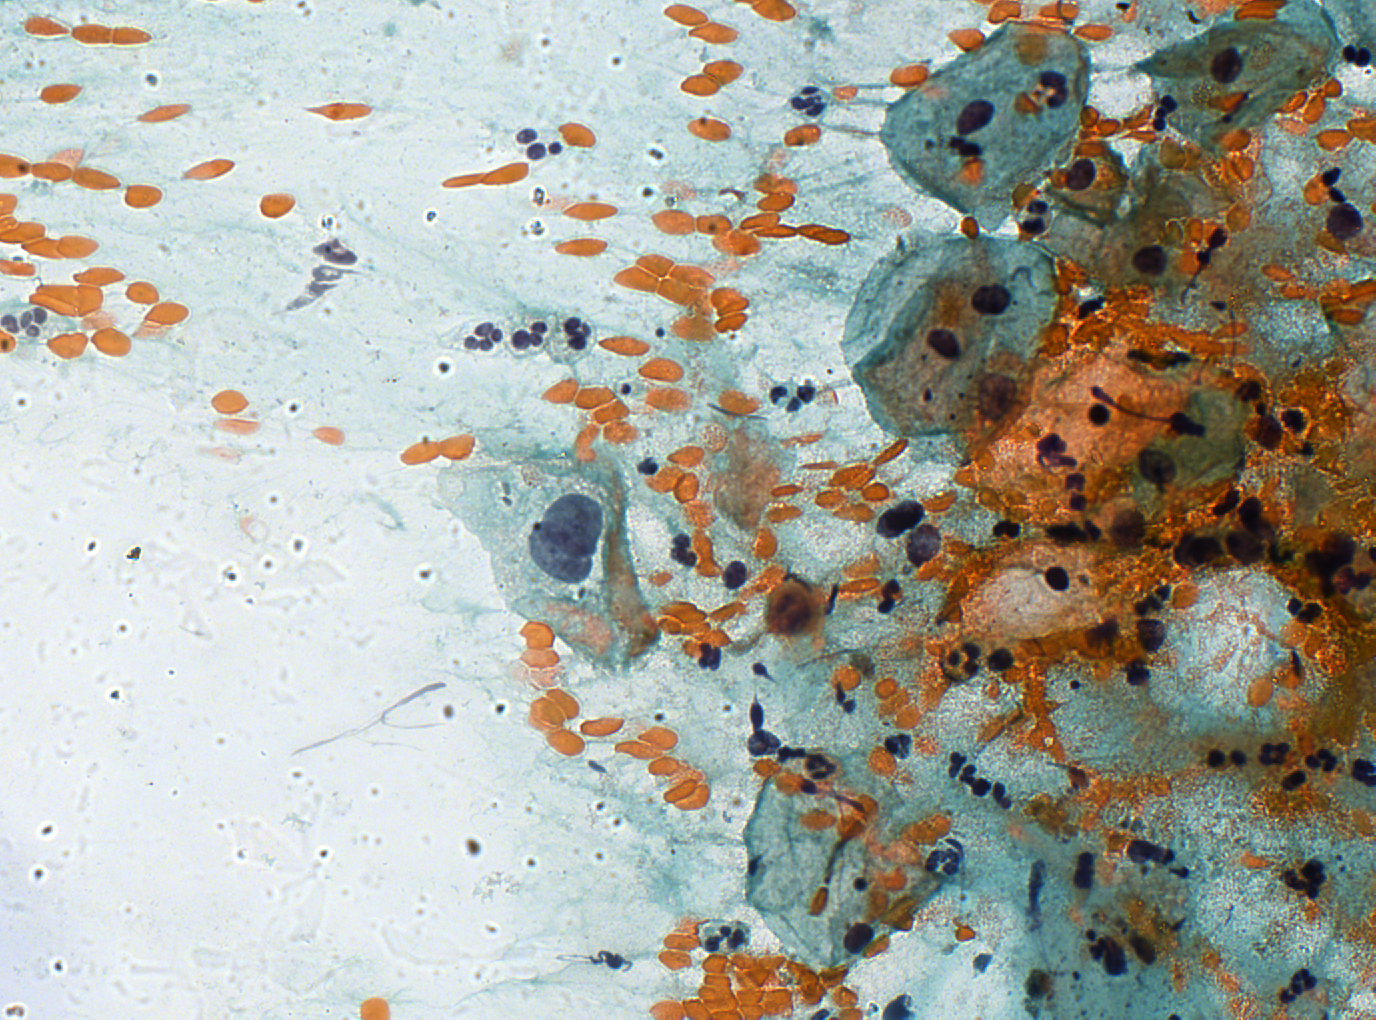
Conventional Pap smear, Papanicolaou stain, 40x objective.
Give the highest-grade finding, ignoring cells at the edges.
Low-grade range, ASC-US to LSIL.
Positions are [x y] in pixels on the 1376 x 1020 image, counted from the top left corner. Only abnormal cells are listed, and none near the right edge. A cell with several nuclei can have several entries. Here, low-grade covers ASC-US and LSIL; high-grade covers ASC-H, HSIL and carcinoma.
Low-grade: [578 520]; [558 555]